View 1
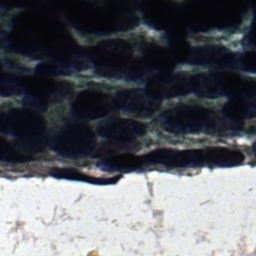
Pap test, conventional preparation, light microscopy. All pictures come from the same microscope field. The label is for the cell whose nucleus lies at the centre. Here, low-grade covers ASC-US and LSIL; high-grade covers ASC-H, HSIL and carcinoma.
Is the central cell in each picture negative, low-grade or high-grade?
Interpretation: high-grade squamous abnormality (ASC-H, HSIL or carcinoma).
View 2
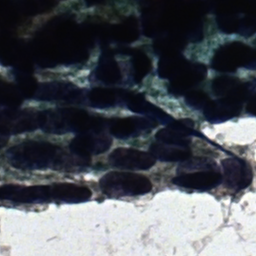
Classified as high-grade squamous abnormality (ASC-H, HSIL or carcinoma).
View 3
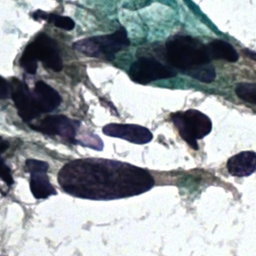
High-grade squamous abnormality (ASC-H, HSIL or carcinoma).
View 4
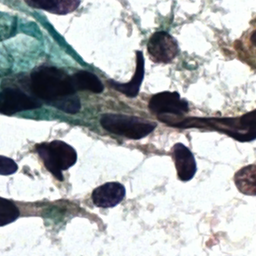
Seen here: high-grade squamous abnormality (ASC-H, HSIL or carcinoma).